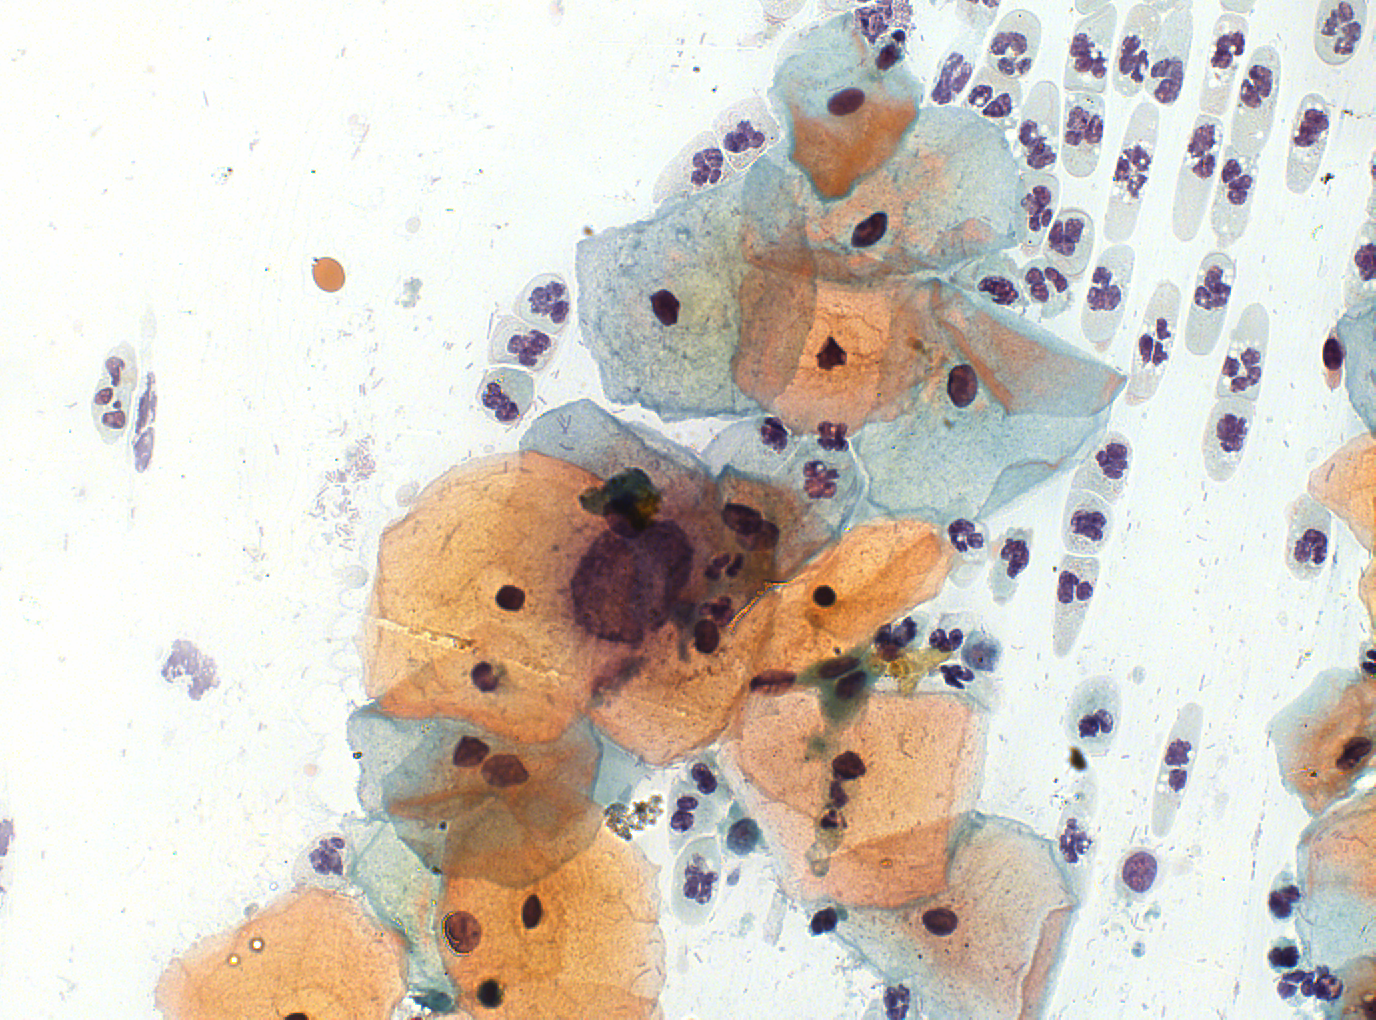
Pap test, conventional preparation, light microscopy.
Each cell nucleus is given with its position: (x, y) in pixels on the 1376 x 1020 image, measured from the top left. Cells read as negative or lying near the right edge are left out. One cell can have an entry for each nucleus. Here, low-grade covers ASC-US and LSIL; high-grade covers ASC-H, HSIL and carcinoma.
Atypical or low-grade squamous change (ASC-US or LSIL) at (627, 584)
Highest grade among these cells: low-grade (ASC-US or LSIL).